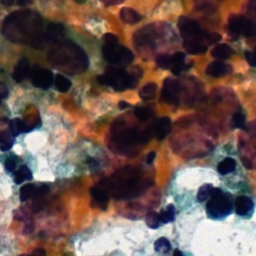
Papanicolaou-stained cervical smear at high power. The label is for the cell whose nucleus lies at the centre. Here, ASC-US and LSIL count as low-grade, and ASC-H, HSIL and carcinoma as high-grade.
Read as high-grade range, ASC-H to squamous cell carcinoma.